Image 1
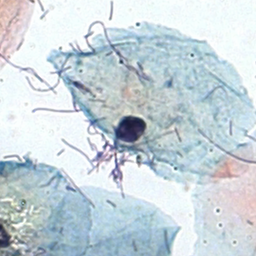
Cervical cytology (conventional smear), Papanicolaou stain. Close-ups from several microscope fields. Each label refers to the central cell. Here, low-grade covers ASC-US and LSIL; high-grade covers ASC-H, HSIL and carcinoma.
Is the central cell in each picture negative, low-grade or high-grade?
Interpretation: negative (NILM).
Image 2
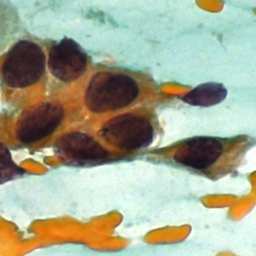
Read as high-grade.
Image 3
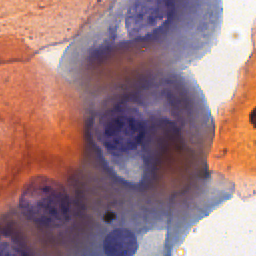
Seen here: low-grade range, ASC-US to LSIL.
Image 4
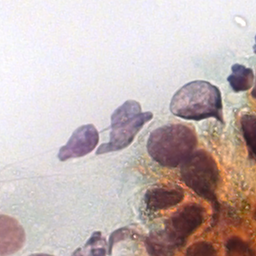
Read as high-grade.
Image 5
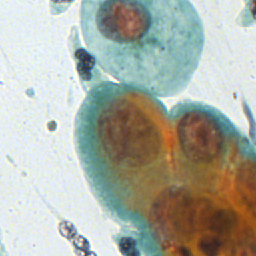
Seen here: high-grade.
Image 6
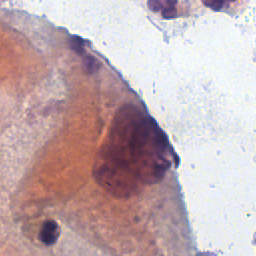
Seen here: low-grade range, ASC-US to LSIL.